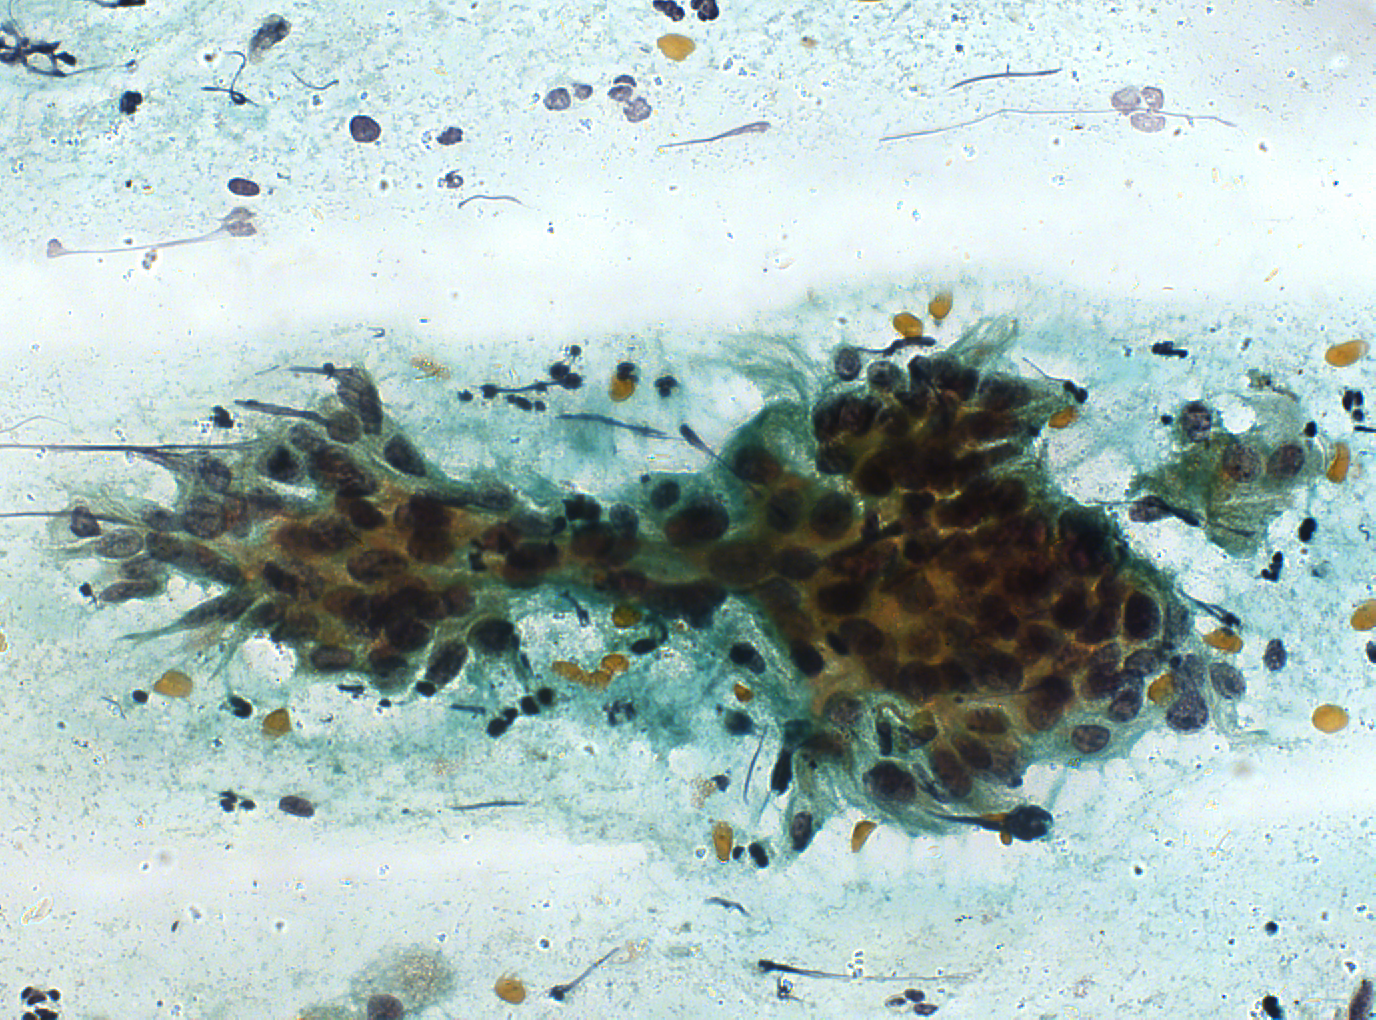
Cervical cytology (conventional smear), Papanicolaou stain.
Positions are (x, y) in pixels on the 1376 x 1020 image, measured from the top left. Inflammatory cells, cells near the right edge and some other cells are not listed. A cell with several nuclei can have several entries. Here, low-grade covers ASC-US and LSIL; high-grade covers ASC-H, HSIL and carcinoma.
High-grade range, ASC-H to squamous cell carcinoma: (847, 362); (949, 369); (888, 373); (958, 381); (998, 386); (914, 399); (365, 406); (857, 412); (824, 421); (890, 421); (1200, 422); (990, 426); (347, 429); (403, 453); (835, 457); (334, 462); (763, 469); (215, 471); (939, 471); (913, 473); (877, 476); (353, 478); (268, 501); (964, 511); (424, 514); (240, 516); (700, 516); (787, 516); (358, 518); (842, 518); (159, 519); (204, 519); (629, 524); (597, 533); (335, 536); (305, 537); (165, 538); (430, 539); (113, 546); (630, 548); (954, 551); (529, 557); (742, 557); (1090, 558); (807, 562); (232, 567); (530, 572); (317, 586); (132, 588); (1105, 589); (920, 592); (435, 601); (699, 601); (670, 602); (240, 603); (405, 604); (1072, 604); (209, 612); (264, 614); (1137, 617); (1095, 619); (297, 626); (792, 627); (487, 632); (404, 634); (858, 636); (803, 648); (335, 652); (1109, 654); (979, 668); (1007, 668); (1195, 671); (445, 672); (944, 672); (918, 677); (1229, 679); (1112, 687); (1055, 692); (1135, 697); (1194, 707); (1049, 711); (983, 723); (1089, 739); (975, 749); (959, 772); (783, 776); (893, 788); (799, 827)
Low-grade: (1243, 458)
Highest grade among these cells: high-grade range, ASC-H to squamous cell carcinoma.